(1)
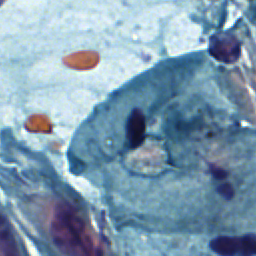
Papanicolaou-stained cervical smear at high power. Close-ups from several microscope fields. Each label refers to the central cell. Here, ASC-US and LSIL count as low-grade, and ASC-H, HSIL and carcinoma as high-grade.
Read as negative for intraepithelial lesion or malignancy (NILM).
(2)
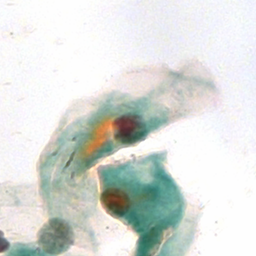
Negative for intraepithelial lesion or malignancy (NILM).
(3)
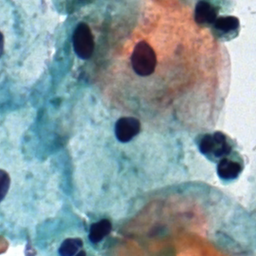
Classified as negative for intraepithelial lesion or malignancy (NILM).
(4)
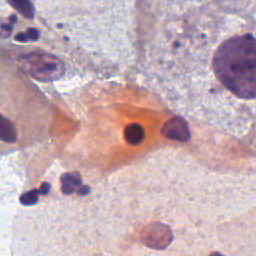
Seen here: negative for intraepithelial lesion or malignancy (NILM).
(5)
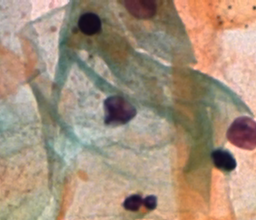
Interpretation: negative for intraepithelial lesion or malignancy (NILM).